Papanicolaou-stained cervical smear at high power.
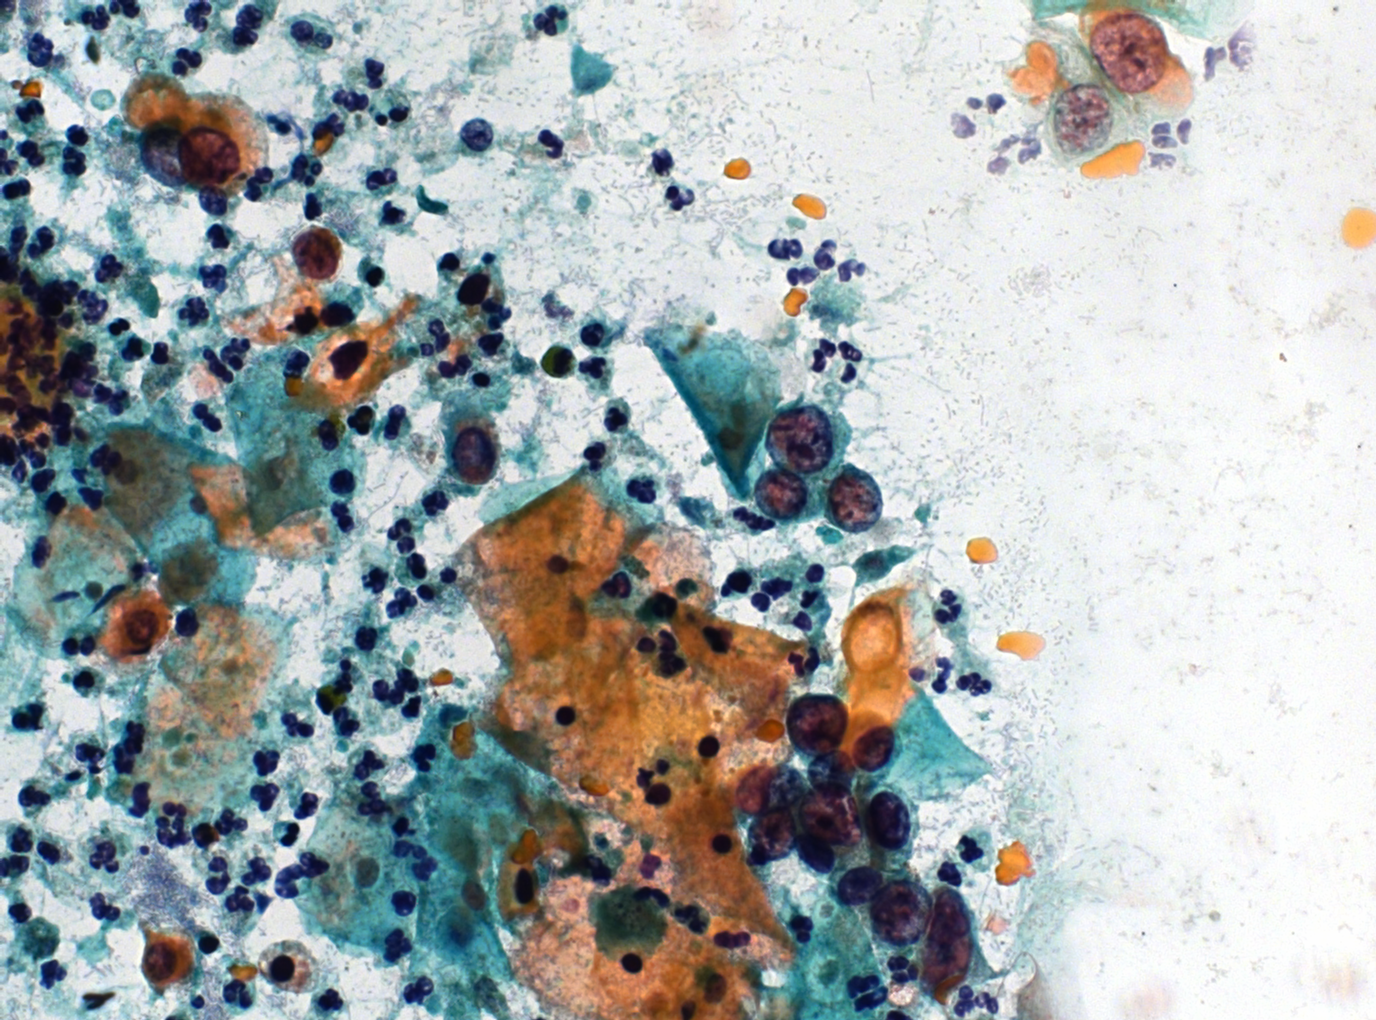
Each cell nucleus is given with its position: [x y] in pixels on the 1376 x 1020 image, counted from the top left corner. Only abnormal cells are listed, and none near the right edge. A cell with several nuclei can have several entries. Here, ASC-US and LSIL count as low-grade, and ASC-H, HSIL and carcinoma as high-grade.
High-grade: [1136 54]; [1083 120]; [162 143]; [207 156]; [308 252]; [807 435]; [467 455]; [777 486]; [857 497]; [142 626]; [818 723]; [878 746]; [830 776]; [771 785]; [887 815]; [825 822]; [776 834]; [818 852]; [860 882]; [911 909]; [951 950]; [159 964]; [285 966]
Low-grade range, ASC-US to LSIL: [475 288]; [351 355]
Most severe finding listed: high-grade range, ASC-H to squamous cell carcinoma.